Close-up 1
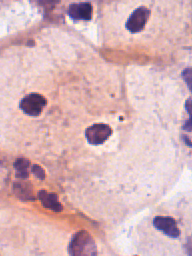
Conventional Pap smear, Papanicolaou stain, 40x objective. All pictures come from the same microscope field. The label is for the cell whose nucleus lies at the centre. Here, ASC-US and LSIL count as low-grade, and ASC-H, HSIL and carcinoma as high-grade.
Grade: negative for intraepithelial lesion or malignancy (NILM)
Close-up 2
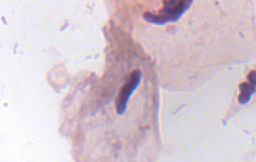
Grade: negative for intraepithelial lesion or malignancy (NILM)